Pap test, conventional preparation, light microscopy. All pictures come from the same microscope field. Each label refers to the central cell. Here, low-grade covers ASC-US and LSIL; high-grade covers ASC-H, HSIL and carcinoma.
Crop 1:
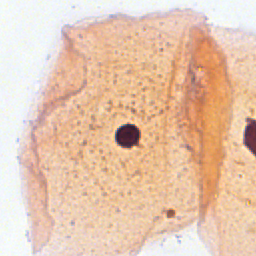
Classified as negative for intraepithelial lesion or malignancy (NILM).
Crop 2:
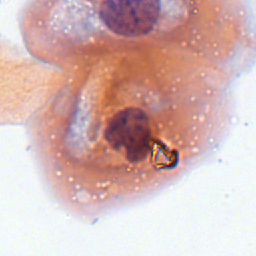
Low-grade.